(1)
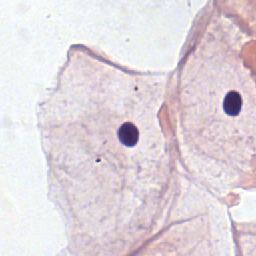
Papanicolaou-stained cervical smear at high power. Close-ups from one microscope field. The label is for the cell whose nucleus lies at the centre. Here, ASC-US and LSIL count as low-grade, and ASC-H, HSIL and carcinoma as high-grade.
Read as negative (NILM).
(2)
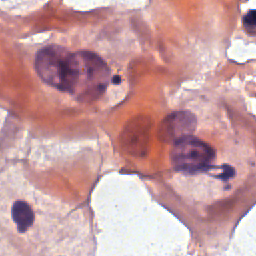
Interpretation: low-grade.
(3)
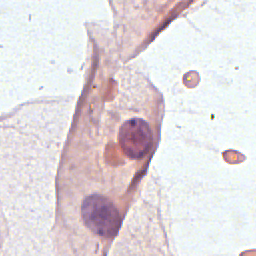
Classified as negative (NILM).
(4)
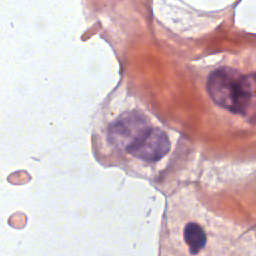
Classified as low-grade.
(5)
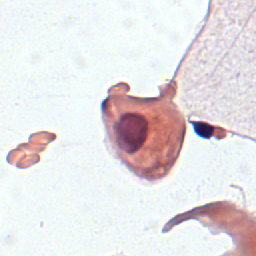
Classified as negative (NILM).
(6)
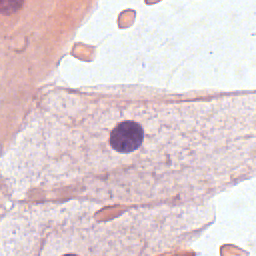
Classified as negative (NILM).